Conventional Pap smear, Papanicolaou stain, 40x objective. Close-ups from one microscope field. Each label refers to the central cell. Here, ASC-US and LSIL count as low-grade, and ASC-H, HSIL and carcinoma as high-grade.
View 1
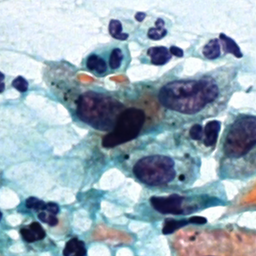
Seen here: high-grade (ASC-H or worse).
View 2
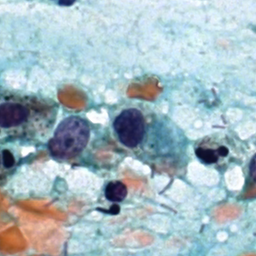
Read as high-grade (ASC-H or worse).
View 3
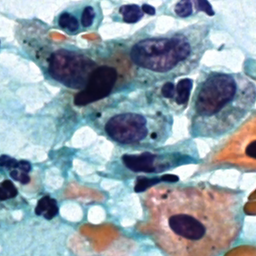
Interpretation: high-grade (ASC-H or worse).
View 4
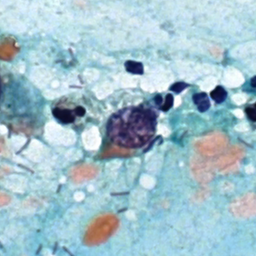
Interpretation: high-grade (ASC-H or worse).
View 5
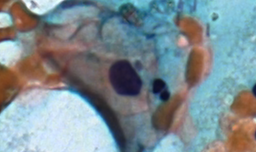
Negative for intraepithelial lesion or malignancy (NILM).